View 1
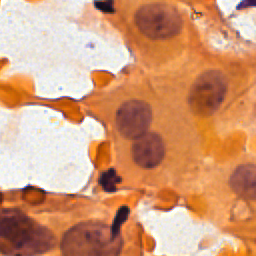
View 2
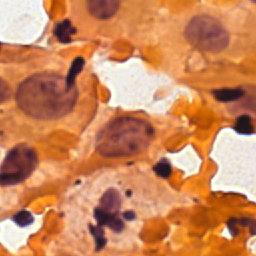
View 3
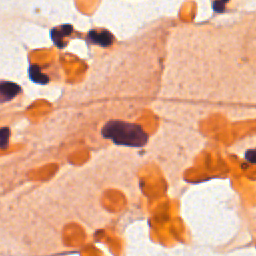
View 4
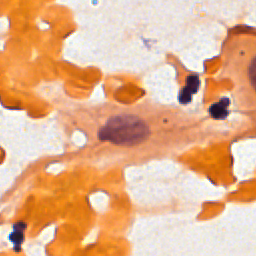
Conventional Pap smear, Papanicolaou stain, 40x objective.
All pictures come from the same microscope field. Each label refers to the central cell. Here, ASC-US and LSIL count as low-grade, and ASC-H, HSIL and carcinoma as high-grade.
View 1: negative for intraepithelial lesion or malignancy (NILM)
View 2: atypical or low-grade squamous change (ASC-US or LSIL)
View 3: negative for intraepithelial lesion or malignancy (NILM)
View 4: negative for intraepithelial lesion or malignancy (NILM)